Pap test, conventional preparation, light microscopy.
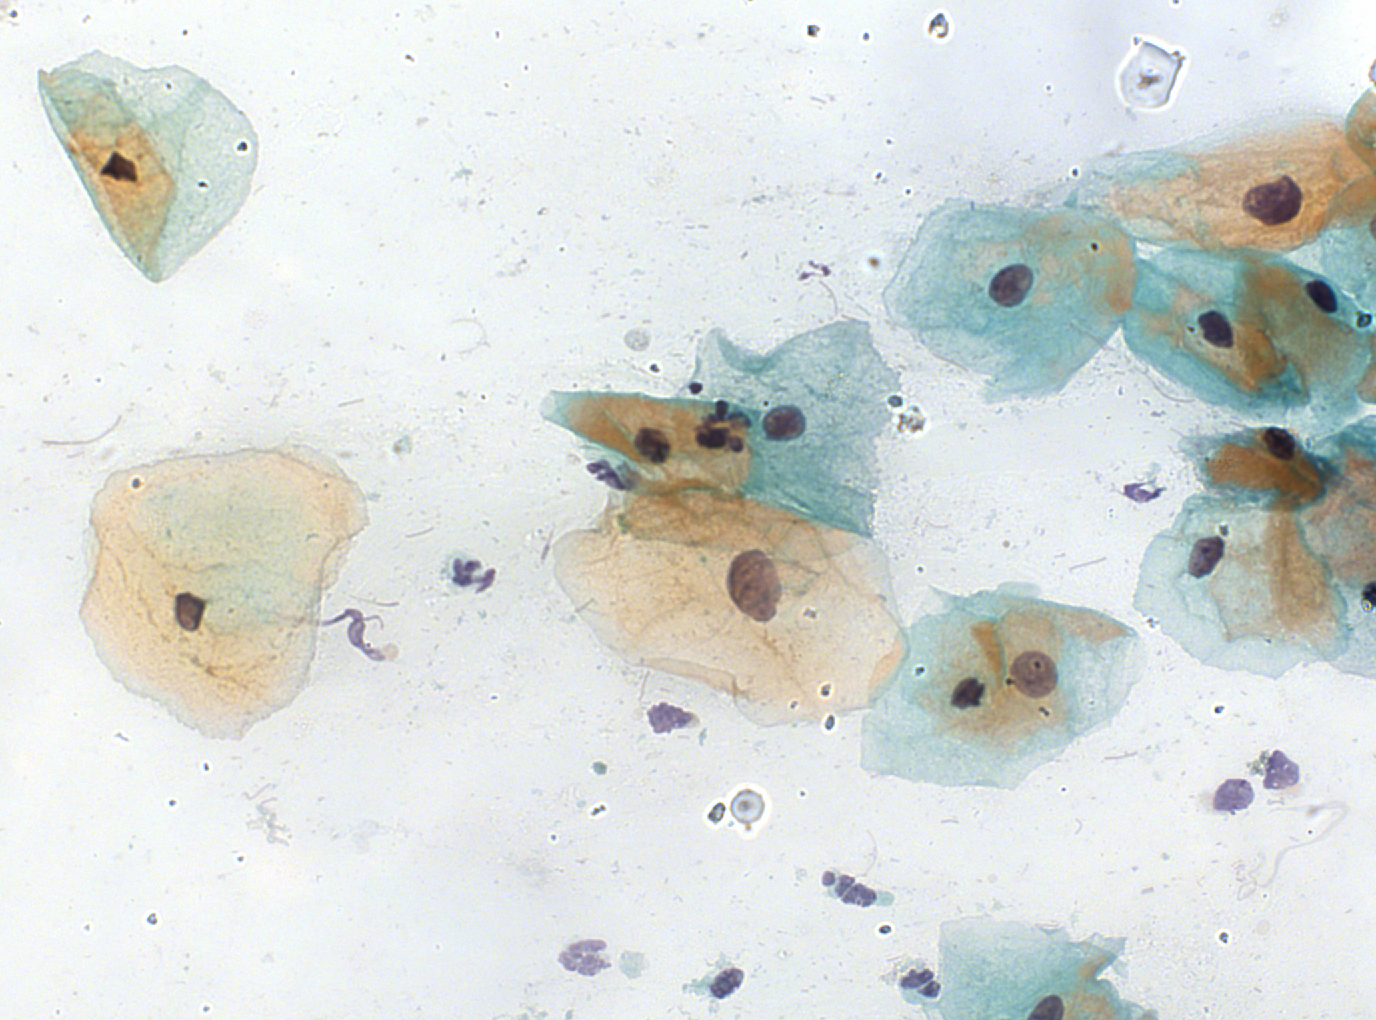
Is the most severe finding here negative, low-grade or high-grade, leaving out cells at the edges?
Low-grade (ASC-US or LSIL).
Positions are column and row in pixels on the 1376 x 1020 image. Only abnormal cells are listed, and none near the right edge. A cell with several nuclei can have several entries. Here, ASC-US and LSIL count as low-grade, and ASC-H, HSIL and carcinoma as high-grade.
Atypical or low-grade squamous change (ASC-US or LSIL) at column 755, row 586